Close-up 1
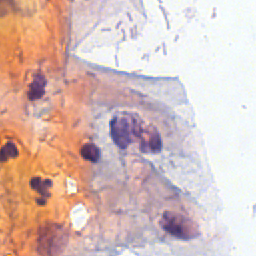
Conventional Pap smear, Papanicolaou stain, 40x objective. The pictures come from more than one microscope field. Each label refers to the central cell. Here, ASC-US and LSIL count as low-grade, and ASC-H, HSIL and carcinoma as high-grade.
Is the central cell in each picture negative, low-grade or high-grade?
Interpretation: negative (NILM).
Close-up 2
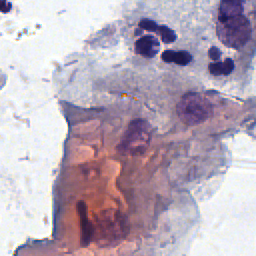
Interpretation: negative (NILM).